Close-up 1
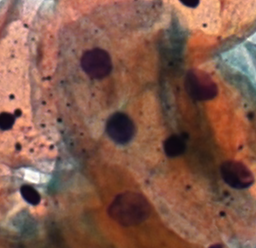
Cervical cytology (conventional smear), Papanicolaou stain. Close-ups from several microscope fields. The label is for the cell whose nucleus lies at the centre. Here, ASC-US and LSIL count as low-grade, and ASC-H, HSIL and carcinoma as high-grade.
Interpretation: negative (NILM).
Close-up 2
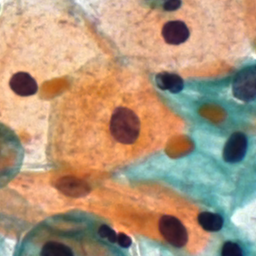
Negative (NILM).
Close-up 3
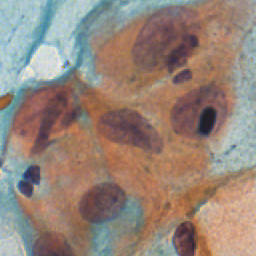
Low-grade (ASC-US or LSIL).
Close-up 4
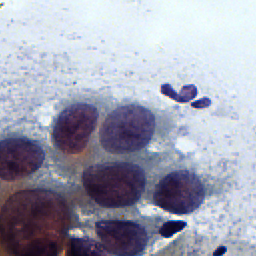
Classified as high-grade (ASC-H or worse).